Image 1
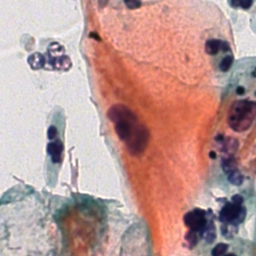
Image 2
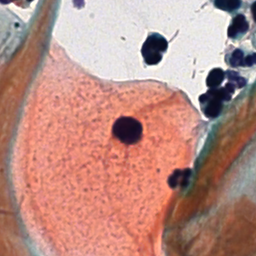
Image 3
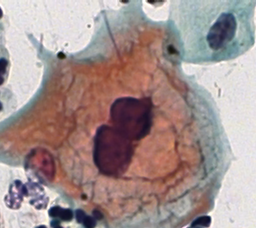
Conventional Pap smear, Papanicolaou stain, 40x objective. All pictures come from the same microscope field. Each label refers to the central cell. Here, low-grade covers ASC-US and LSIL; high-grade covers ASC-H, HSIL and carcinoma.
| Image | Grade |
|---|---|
| 1 | atypical or low-grade squamous change (ASC-US or LSIL) |
| 2 | NILM |
| 3 | atypical or low-grade squamous change (ASC-US or LSIL) |